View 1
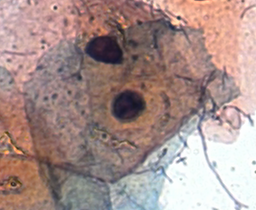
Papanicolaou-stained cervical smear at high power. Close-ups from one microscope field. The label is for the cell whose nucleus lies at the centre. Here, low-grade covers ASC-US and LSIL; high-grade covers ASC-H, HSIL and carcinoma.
Interpretation: negative (NILM).
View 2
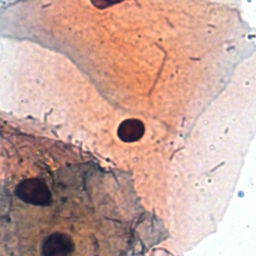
Read as negative (NILM).
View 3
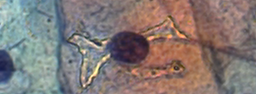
Interpretation: negative (NILM).